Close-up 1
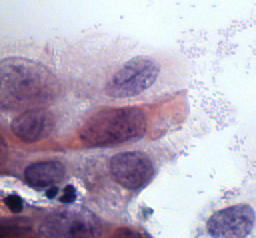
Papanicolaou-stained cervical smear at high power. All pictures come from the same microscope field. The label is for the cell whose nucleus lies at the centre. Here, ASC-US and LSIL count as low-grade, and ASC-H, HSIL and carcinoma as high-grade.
Grade: high-grade range, ASC-H to squamous cell carcinoma
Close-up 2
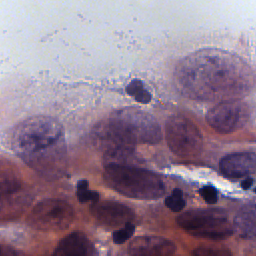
Grade: high-grade range, ASC-H to squamous cell carcinoma
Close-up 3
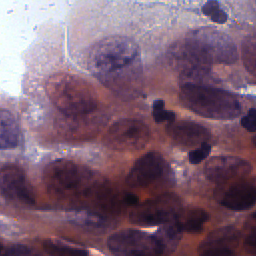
Grade: high-grade range, ASC-H to squamous cell carcinoma
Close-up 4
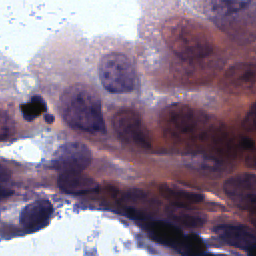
Grade: high-grade range, ASC-H to squamous cell carcinoma
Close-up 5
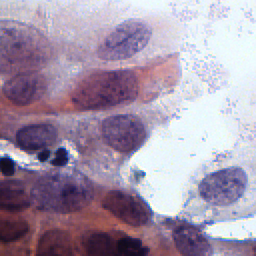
Grade: high-grade range, ASC-H to squamous cell carcinoma